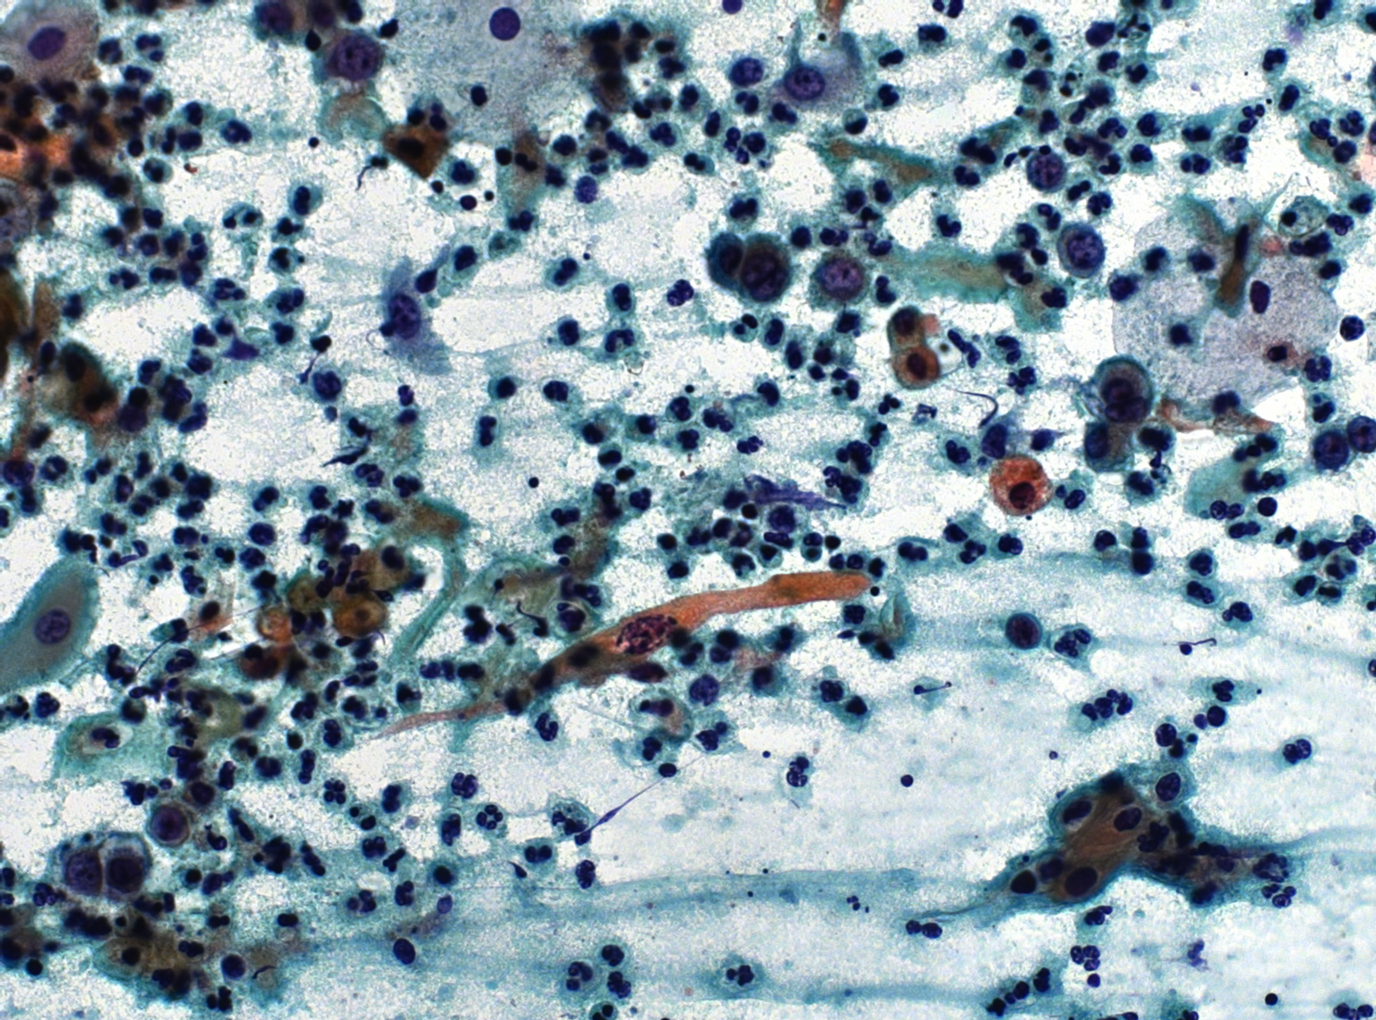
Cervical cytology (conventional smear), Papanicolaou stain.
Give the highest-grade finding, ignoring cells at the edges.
High-grade range, ASC-H to squamous cell carcinoma.
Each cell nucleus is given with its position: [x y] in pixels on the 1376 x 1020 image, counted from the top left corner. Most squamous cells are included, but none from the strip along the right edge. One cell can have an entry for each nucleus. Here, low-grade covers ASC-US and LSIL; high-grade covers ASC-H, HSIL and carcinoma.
Low-grade at [503 19]
Low-grade at [46 39]
High-grade at [359 62]
High-grade at [808 82]
High-grade at [1042 165]
High-grade at [1092 244]
High-grade at [760 274]
High-grade at [840 278]
High-grade at [407 307]
High-grade at [1123 400]
High-grade at [1023 495]
Low-grade at [56 622]
High-grade at [644 634]
Low-grade at [1166 783]
Low-grade at [1072 803]
Low-grade at [1128 813]
High-grade at [174 825]
High-grade at [132 871]
High-grade at [84 874]
Low-grade at [1080 878]
Low-grade at [1021 879]
Listed nuclei by grade: 13 high-grade and 8 low-grade.